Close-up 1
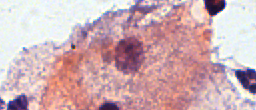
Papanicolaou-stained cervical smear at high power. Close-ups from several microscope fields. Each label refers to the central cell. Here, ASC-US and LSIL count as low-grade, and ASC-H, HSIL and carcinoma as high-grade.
Seen here: negative (NILM).
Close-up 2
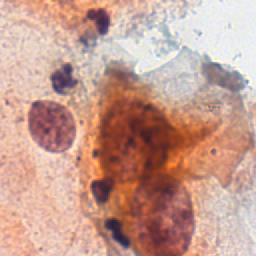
Read as atypical or low-grade squamous change (ASC-US or LSIL).
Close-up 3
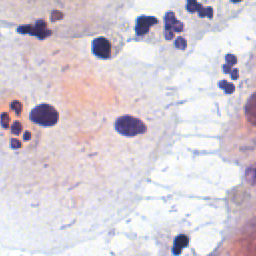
Read as negative (NILM).
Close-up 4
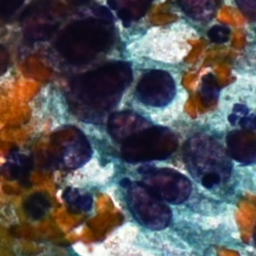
High-grade squamous abnormality (ASC-H, HSIL or carcinoma).
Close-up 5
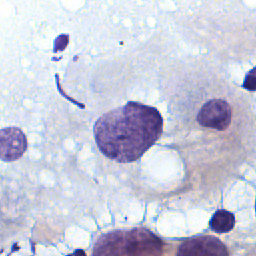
Seen here: high-grade squamous abnormality (ASC-H, HSIL or carcinoma).